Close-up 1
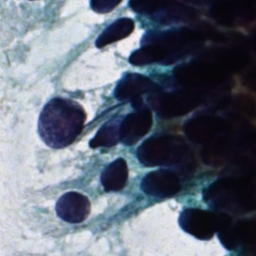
Papanicolaou-stained cervical smear at high power.
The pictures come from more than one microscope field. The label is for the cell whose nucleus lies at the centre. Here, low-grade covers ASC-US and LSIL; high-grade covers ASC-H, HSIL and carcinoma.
Read as high-grade squamous abnormality (ASC-H, HSIL or carcinoma).
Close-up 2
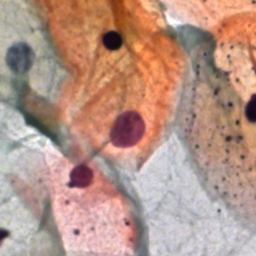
Read as NILM.
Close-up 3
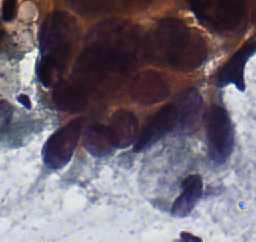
High-grade squamous abnormality (ASC-H, HSIL or carcinoma).
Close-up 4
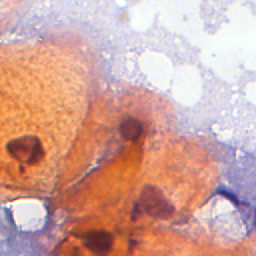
Interpretation: NILM.